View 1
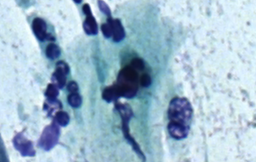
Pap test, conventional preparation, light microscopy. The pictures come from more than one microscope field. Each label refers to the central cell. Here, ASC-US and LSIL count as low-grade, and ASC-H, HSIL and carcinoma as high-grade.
Grade: negative for intraepithelial lesion or malignancy (NILM)
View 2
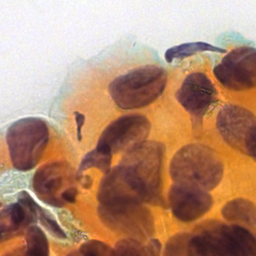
Grade: high-grade range, ASC-H to squamous cell carcinoma
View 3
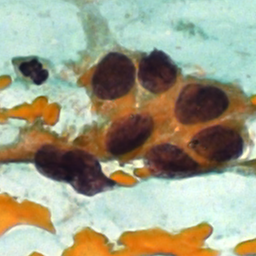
Grade: high-grade range, ASC-H to squamous cell carcinoma
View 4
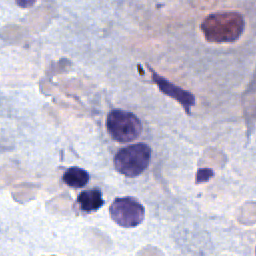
Grade: negative for intraepithelial lesion or malignancy (NILM)
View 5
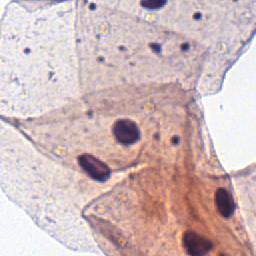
Grade: negative for intraepithelial lesion or malignancy (NILM)
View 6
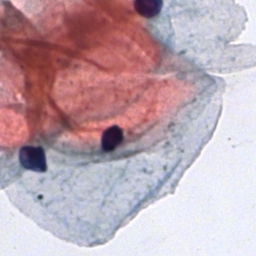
Grade: negative for intraepithelial lesion or malignancy (NILM)